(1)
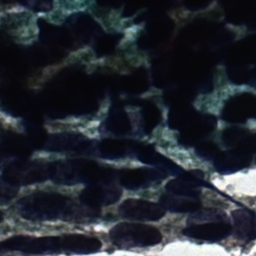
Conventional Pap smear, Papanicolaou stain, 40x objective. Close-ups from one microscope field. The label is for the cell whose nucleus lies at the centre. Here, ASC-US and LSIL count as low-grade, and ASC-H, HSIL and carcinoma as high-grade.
Grade: high-grade squamous abnormality (ASC-H, HSIL or carcinoma)
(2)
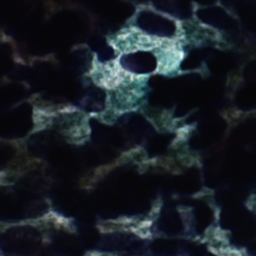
Grade: high-grade squamous abnormality (ASC-H, HSIL or carcinoma)
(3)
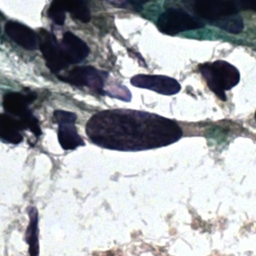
Grade: high-grade squamous abnormality (ASC-H, HSIL or carcinoma)